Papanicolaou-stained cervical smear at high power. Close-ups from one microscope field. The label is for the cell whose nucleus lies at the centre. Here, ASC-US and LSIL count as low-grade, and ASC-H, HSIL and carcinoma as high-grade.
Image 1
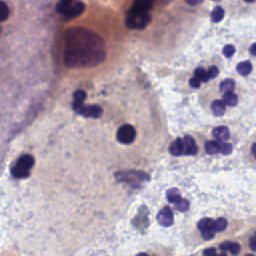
{"grade": "NILM"}
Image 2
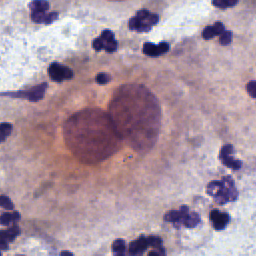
{"grade": "low-grade"}
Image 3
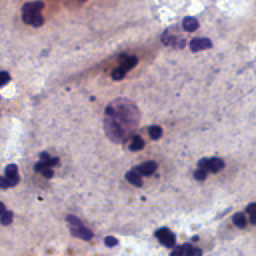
{"grade": "NILM"}
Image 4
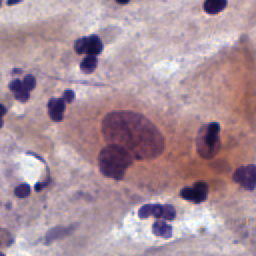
{"grade": "low-grade"}